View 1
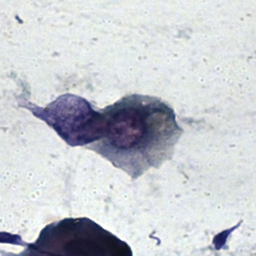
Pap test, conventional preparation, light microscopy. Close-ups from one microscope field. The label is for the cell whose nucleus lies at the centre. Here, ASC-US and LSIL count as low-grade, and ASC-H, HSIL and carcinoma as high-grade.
Low-grade.
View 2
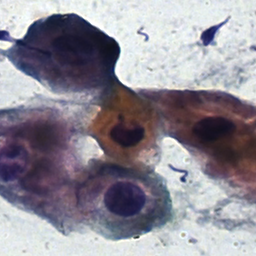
Low-grade.
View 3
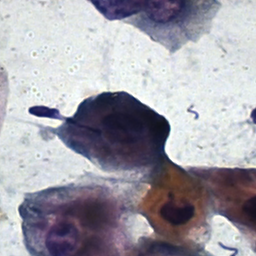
Low-grade.
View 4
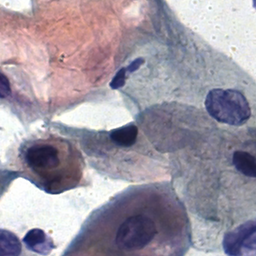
Classified as negative (NILM).
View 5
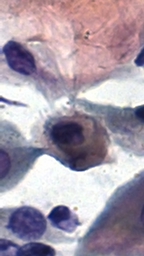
Read as low-grade.
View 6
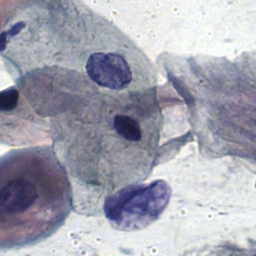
Classified as negative (NILM).